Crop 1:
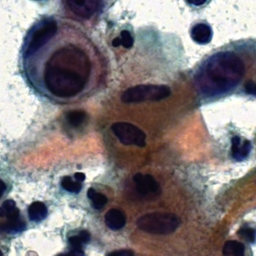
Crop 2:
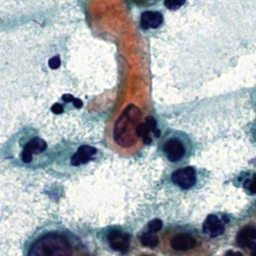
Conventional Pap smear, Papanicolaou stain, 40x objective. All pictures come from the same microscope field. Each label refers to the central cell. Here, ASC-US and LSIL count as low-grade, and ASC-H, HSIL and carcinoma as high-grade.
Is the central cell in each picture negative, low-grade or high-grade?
Crop 1: low-grade (ASC-US or LSIL)
Crop 2: low-grade (ASC-US or LSIL)